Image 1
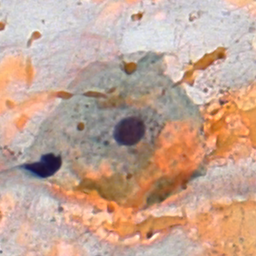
Conventional Pap smear, Papanicolaou stain, 40x objective.
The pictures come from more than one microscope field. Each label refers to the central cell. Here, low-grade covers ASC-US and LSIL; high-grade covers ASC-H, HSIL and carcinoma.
{"grade": "NILM"}
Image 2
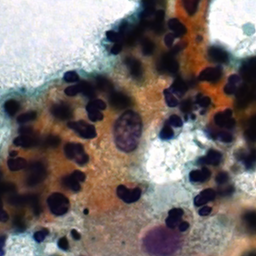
{"grade": "low-grade"}
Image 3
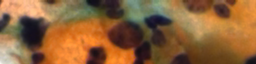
{"grade": "NILM"}
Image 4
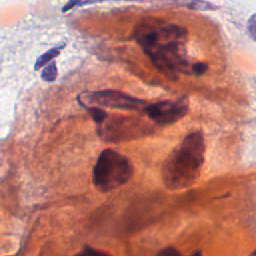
{"grade": "low-grade"}
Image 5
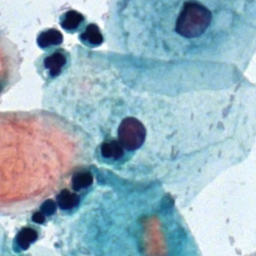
{"grade": "NILM"}
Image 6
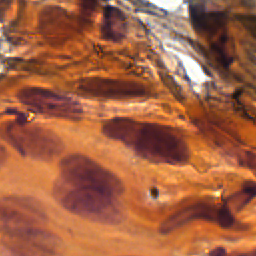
{"grade": "low-grade"}